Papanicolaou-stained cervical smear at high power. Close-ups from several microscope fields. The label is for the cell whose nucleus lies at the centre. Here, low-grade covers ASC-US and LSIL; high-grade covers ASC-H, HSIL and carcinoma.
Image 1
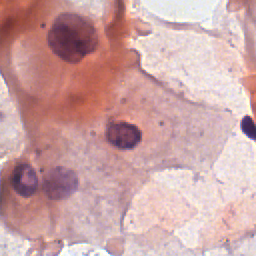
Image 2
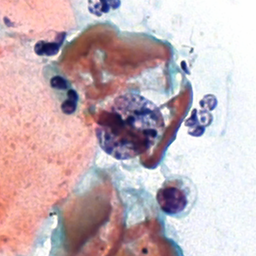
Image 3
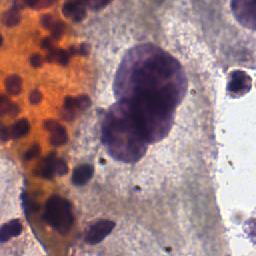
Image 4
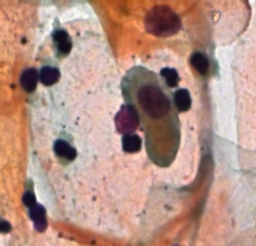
Image 1: negative for intraepithelial lesion or malignancy (NILM)
Image 2: low-grade
Image 3: low-grade
Image 4: negative for intraepithelial lesion or malignancy (NILM)